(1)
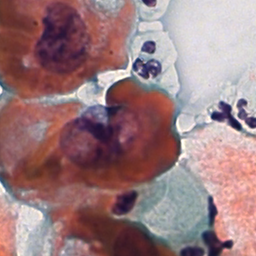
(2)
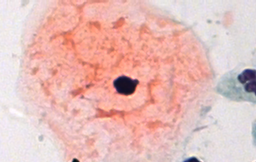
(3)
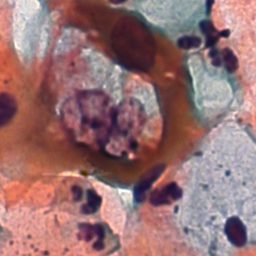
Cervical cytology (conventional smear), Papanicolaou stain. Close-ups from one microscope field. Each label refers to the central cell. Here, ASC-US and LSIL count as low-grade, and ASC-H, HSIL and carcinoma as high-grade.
Image 1: atypical or low-grade squamous change (ASC-US or LSIL)
Image 2: negative for intraepithelial lesion or malignancy (NILM)
Image 3: atypical or low-grade squamous change (ASC-US or LSIL)